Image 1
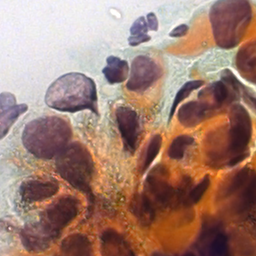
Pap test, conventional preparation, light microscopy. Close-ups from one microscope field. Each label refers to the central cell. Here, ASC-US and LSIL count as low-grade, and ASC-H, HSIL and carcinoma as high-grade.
Grade: high-grade squamous abnormality (ASC-H, HSIL or carcinoma)
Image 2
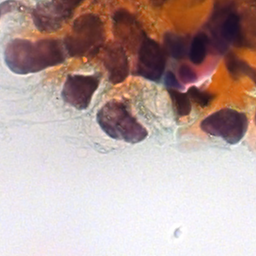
Grade: high-grade squamous abnormality (ASC-H, HSIL or carcinoma)
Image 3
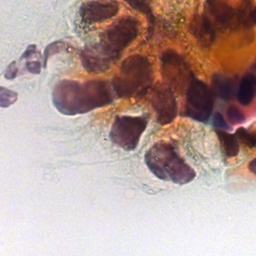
Grade: high-grade squamous abnormality (ASC-H, HSIL or carcinoma)